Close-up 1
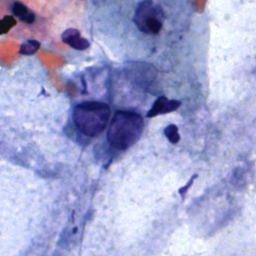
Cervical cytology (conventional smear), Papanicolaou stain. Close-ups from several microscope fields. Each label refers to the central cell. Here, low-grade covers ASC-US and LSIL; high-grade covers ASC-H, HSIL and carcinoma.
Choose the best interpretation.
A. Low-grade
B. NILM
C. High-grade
B. NILM
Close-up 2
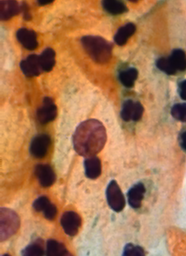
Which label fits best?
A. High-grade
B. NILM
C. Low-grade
B. NILM